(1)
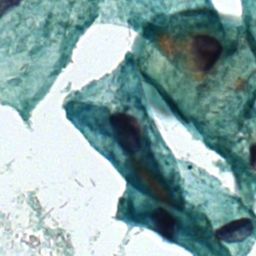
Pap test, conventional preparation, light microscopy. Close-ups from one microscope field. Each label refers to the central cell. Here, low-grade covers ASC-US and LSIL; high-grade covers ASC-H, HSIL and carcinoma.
Interpretation: negative (NILM).
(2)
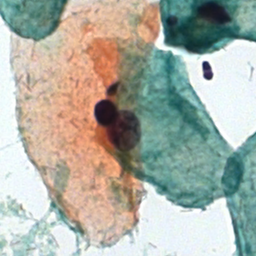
Negative (NILM).
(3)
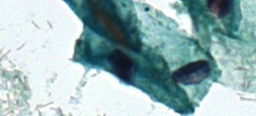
Negative (NILM).